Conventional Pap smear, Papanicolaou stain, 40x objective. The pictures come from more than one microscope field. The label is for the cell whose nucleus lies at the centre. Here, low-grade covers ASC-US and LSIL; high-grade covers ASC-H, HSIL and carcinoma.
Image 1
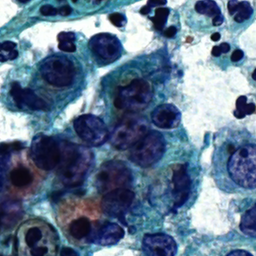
Seen here: high-grade.
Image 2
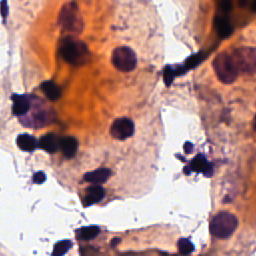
Seen here: negative (NILM).
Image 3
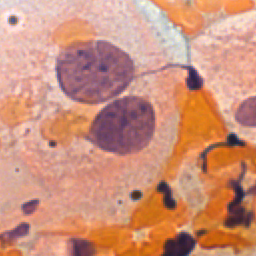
Low-grade range, ASC-US to LSIL.
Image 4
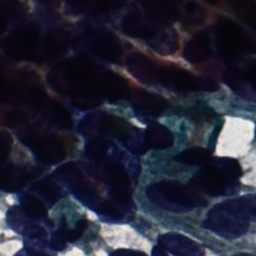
High-grade.
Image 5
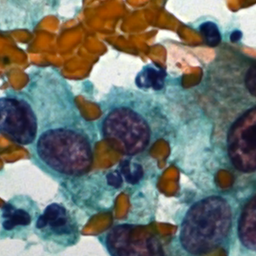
Classified as high-grade.